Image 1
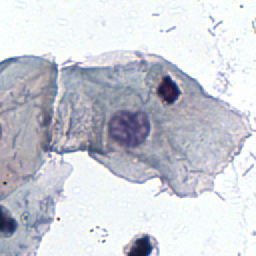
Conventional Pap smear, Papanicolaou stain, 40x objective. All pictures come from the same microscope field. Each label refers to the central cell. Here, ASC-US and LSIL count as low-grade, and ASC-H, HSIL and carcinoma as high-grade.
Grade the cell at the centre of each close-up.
Negative (NILM).
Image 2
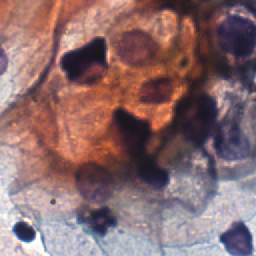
Seen here: low-grade.
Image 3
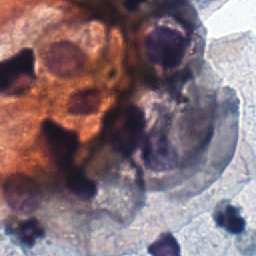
Classified as low-grade.